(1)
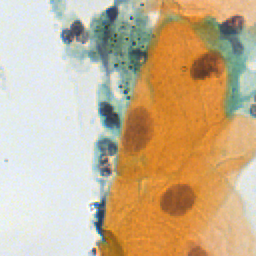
Cervical cytology (conventional smear), Papanicolaou stain.
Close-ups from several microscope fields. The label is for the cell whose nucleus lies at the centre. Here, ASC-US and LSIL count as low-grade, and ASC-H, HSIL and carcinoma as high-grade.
Read as negative (NILM).
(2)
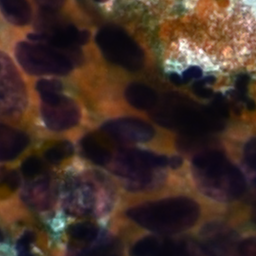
High-grade range, ASC-H to squamous cell carcinoma.
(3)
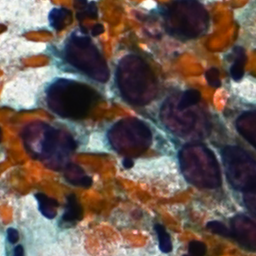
High-grade range, ASC-H to squamous cell carcinoma.
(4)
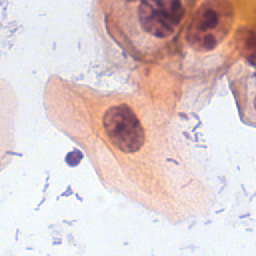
Interpretation: low-grade range, ASC-US to LSIL.
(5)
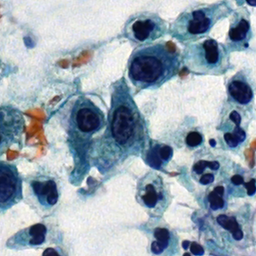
Seen here: high-grade range, ASC-H to squamous cell carcinoma.